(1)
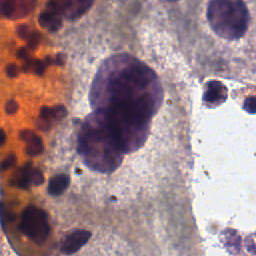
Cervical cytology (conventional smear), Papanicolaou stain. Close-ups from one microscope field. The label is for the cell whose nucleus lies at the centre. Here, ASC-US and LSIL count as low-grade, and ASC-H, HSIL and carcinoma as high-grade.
Grade: atypical or low-grade squamous change (ASC-US or LSIL)
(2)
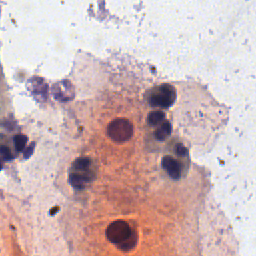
Grade: NILM
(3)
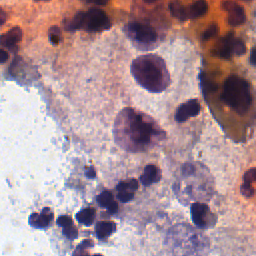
Grade: NILM